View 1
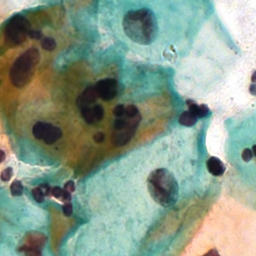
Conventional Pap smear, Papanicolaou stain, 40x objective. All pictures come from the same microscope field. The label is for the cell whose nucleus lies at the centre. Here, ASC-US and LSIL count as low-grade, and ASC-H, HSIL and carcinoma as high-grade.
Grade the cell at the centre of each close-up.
Negative (NILM).
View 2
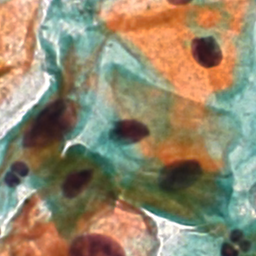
Negative (NILM).
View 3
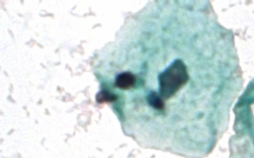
Interpretation: negative (NILM).
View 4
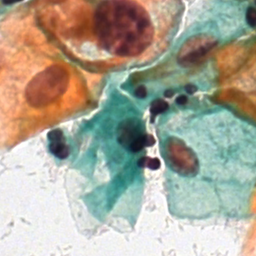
Interpretation: negative (NILM).
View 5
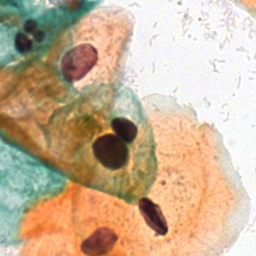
Classified as negative (NILM).